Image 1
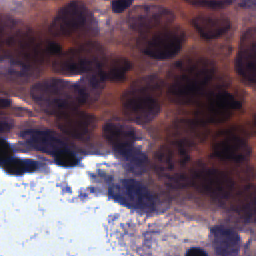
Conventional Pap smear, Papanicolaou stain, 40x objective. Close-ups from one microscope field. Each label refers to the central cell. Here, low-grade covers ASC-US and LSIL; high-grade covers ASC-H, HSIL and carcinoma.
Classified as high-grade range, ASC-H to squamous cell carcinoma.
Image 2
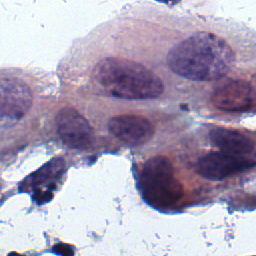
High-grade range, ASC-H to squamous cell carcinoma.
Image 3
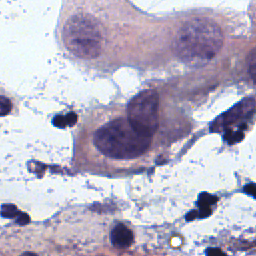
High-grade range, ASC-H to squamous cell carcinoma.
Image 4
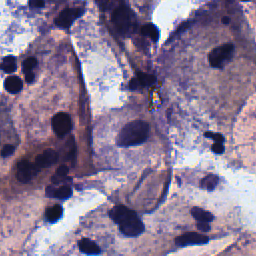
Read as NILM.
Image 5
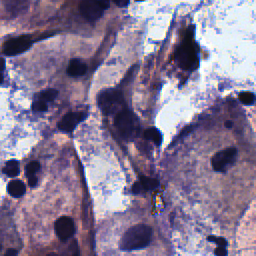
NILM.
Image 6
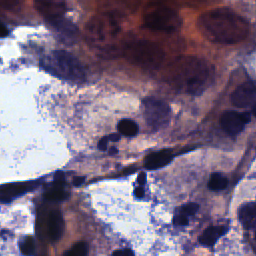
Classified as NILM.